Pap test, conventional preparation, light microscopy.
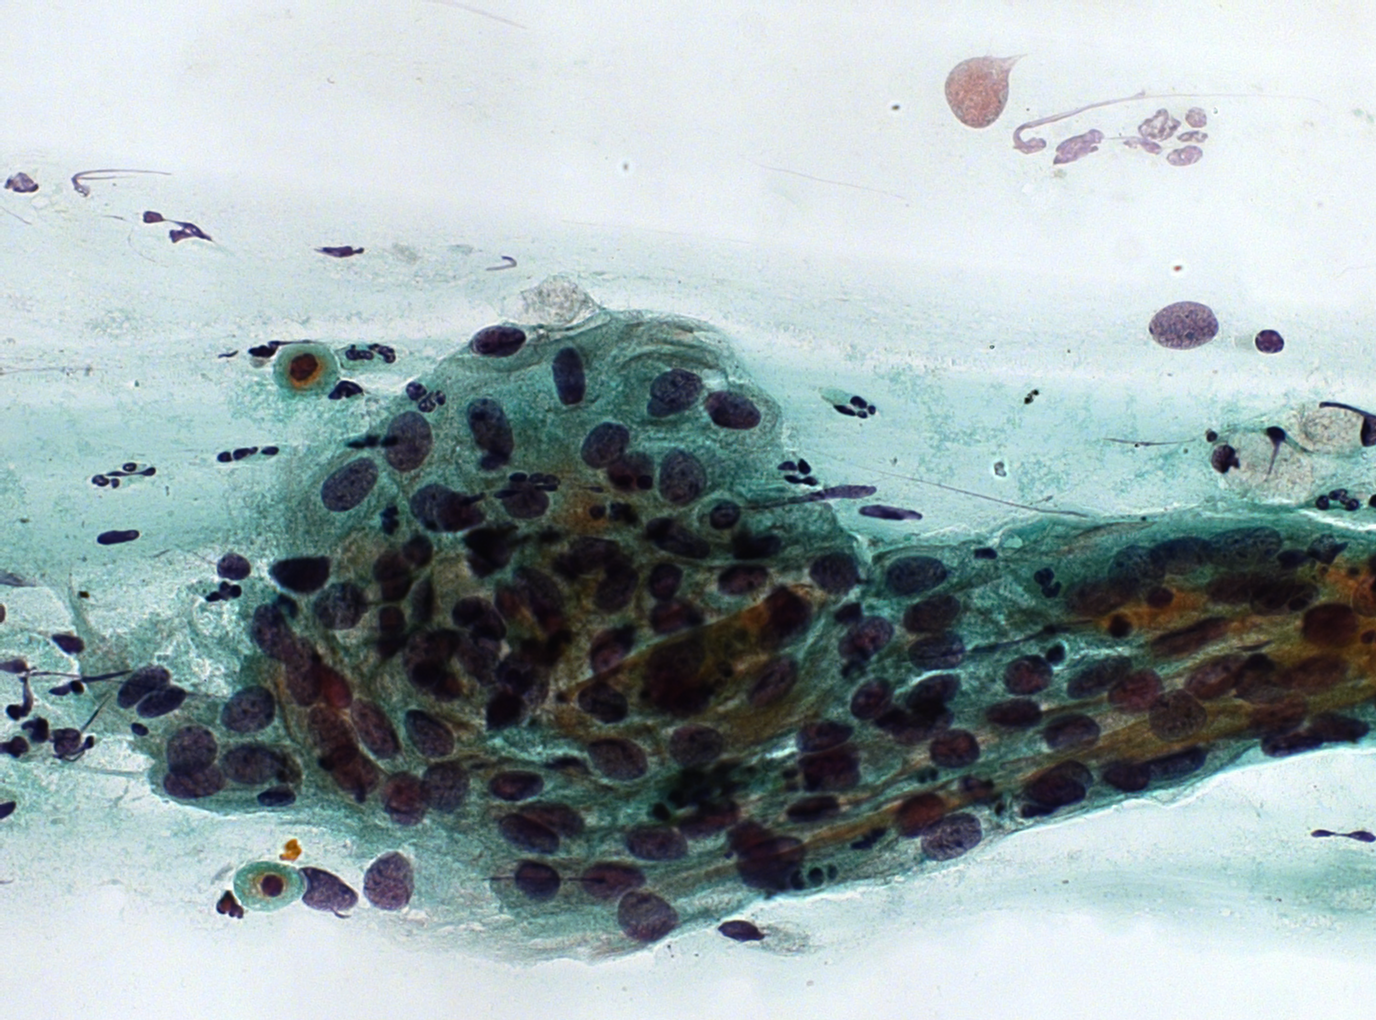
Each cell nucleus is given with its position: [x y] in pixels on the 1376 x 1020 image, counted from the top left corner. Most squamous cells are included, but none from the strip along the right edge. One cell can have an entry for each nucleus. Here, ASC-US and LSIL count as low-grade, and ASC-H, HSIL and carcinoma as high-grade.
- [496 337]: high-grade
- [576 376]: high-grade
- [677 386]: high-grade
- [732 407]: high-grade
- [501 425]: high-grade
- [412 437]: high-grade
- [609 440]: high-grade
- [681 476]: high-grade
- [356 480]: high-grade
- [524 498]: high-grade
- [442 507]: high-grade
- [677 538]: high-grade
- [1246 548]: high-grade
- [416 549]: high-grade
- [596 552]: high-grade
- [1183 554]: high-grade
- [390 557]: high-grade
- [844 570]: high-grade
- [1142 571]: high-grade
- [913 576]: high-grade
- [667 577]: high-grade
- [750 580]: high-grade
- [399 582]: high-grade
- [622 587]: high-grade
- [1096 596]: high-grade
- [431 598]: high-grade
- [344 605]: high-grade
- [471 606]: high-grade
- [932 609]: high-grade
- [269 612]: high-grade
- [391 620]: high-grade
- [491 623]: high-grade
- [786 625]: high-grade
- [865 633]: high-grade
- [1194 638]: high-grade
- [612 645]: high-grade
- [940 648]: high-grade
- [423 659]: high-grade
- [679 660]: high-grade
- [486 661]: high-grade
- [300 664]: high-grade
- [1100 670]: high-grade
- [1030 673]: high-grade
- [773 675]: high-grade
- [1222 677]: high-grade
- [1267 679]: high-grade
- [143 682]: high-grade
- [450 686]: high-grade
- [333 688]: high-grade
- [1132 691]: high-grade
- [871 695]: high-grade
- [941 695]: high-grade
- [609 701]: high-grade
- [165 702]: high-grade
- [248 707]: high-grade
- [1017 714]: high-grade
- [1175 715]: high-grade
- [930 720]: high-grade
- [825 729]: high-grade
- [379 733]: high-grade
- [433 733]: high-grade
- [1070 733]: high-grade
- [329 735]: high-grade
- [694 741]: high-grade
- [192 743]: high-grade
- [957 747]: high-grade
- [623 755]: high-grade
- [262 765]: high-grade
- [1183 766]: high-grade
- [1130 772]: high-grade
- [192 776]: high-grade
- [838 776]: high-grade
- [447 779]: high-grade
- [520 779]: high-grade
- [1061 786]: high-grade
- [406 789]: high-grade
- [410 805]: high-grade
- [560 808]: high-grade
- [921 812]: high-grade
- [528 832]: high-grade
- [953 837]: high-grade
- [656 840]: high-grade
- [771 857]: high-grade
- [536 876]: high-grade
- [389 878]: high-grade
- [609 878]: high-grade
- [273 887]: NILM
- [323 892]: high-grade
- [650 914]: high-grade
Most severe finding listed: high-grade squamous abnormality (ASC-H, HSIL or carcinoma).